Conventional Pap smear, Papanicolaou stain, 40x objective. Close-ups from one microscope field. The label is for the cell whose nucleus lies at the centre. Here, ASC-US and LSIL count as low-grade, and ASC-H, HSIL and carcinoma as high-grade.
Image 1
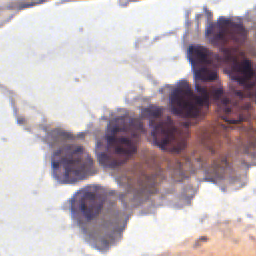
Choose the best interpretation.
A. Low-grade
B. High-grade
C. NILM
C. NILM
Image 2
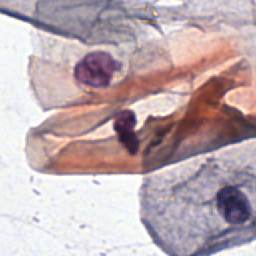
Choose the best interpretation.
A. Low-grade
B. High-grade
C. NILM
A. Low-grade